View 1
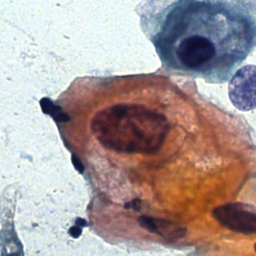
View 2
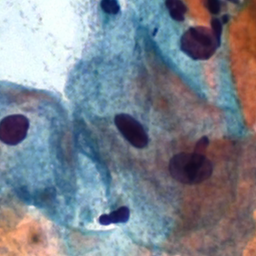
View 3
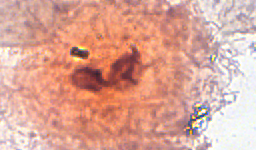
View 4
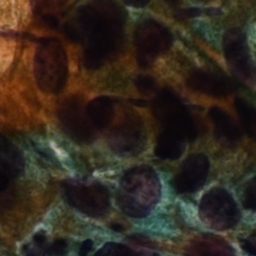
Pap test, conventional preparation, light microscopy.
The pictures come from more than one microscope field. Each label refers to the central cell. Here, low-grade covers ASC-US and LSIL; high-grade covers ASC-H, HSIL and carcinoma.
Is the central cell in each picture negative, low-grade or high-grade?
View 1: low-grade (ASC-US or LSIL)
View 2: NILM
View 3: NILM
View 4: high-grade